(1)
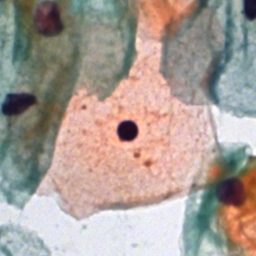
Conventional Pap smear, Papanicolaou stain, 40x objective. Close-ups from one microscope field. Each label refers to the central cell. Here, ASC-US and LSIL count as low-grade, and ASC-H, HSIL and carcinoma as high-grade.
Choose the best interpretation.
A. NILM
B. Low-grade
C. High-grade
A. NILM
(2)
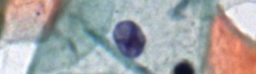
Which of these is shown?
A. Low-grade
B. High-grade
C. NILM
C. NILM
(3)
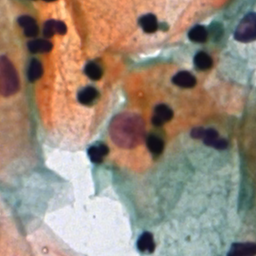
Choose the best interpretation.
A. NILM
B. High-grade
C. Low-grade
A. NILM